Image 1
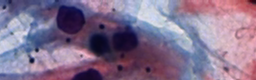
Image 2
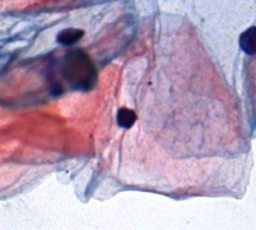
Conventional Pap smear, Papanicolaou stain, 40x objective.
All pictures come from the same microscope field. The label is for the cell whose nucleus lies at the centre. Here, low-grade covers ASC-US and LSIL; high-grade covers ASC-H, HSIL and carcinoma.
Image 1: NILM
Image 2: NILM